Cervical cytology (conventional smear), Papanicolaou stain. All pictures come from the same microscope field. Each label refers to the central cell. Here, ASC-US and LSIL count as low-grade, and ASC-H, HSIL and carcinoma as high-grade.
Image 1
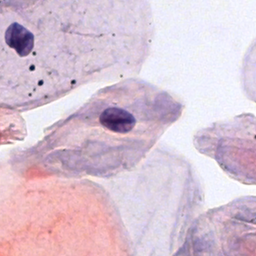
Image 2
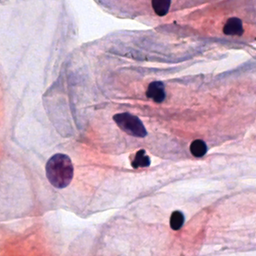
{"image_1": "NILM", "image_2": "NILM"}